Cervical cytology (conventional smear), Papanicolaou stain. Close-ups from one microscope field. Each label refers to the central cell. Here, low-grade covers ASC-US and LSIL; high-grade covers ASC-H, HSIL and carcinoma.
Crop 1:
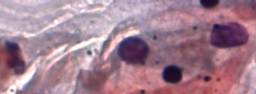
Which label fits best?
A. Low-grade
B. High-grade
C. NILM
C. NILM
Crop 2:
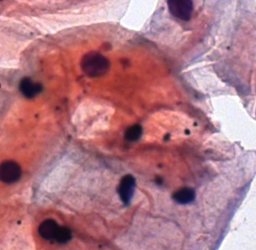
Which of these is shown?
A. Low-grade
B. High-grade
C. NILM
C. NILM